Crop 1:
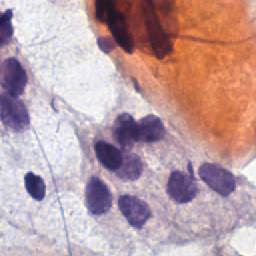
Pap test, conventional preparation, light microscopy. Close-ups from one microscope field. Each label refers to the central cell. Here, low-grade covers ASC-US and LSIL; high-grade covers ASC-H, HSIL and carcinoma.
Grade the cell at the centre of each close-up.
Negative (NILM).
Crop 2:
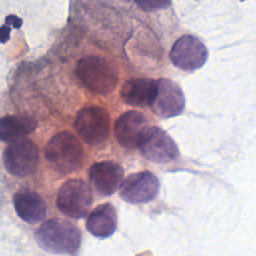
Seen here: negative (NILM).
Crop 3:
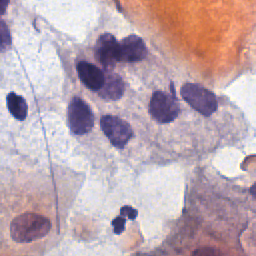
Negative (NILM).
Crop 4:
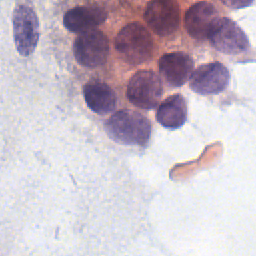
Seen here: negative (NILM).
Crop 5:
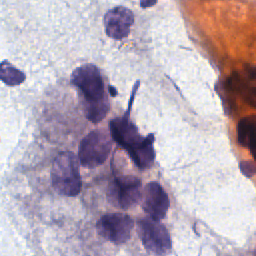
Interpretation: negative (NILM).
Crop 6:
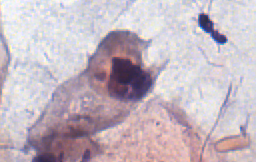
Interpretation: negative (NILM).